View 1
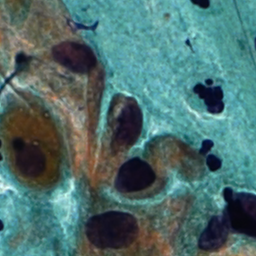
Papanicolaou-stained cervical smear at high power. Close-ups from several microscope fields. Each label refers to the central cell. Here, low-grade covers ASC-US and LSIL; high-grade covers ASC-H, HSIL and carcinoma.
High-grade range, ASC-H to squamous cell carcinoma.
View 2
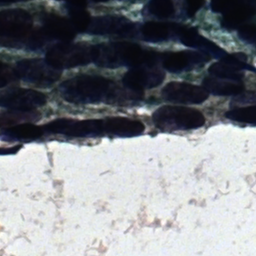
Seen here: high-grade range, ASC-H to squamous cell carcinoma.
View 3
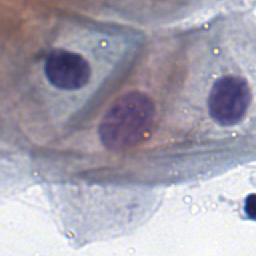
Read as low-grade range, ASC-US to LSIL.
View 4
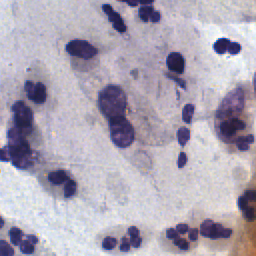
Negative for intraepithelial lesion or malignancy (NILM).
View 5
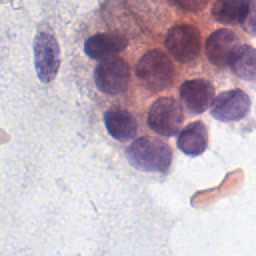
Read as negative for intraepithelial lesion or malignancy (NILM).
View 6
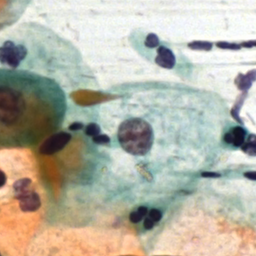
Classified as negative for intraepithelial lesion or malignancy (NILM).
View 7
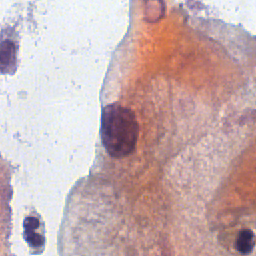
Classified as low-grade range, ASC-US to LSIL.
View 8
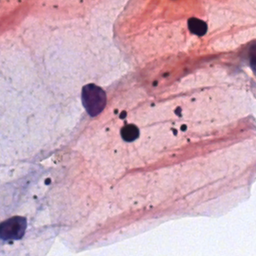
Classified as negative for intraepithelial lesion or malignancy (NILM).